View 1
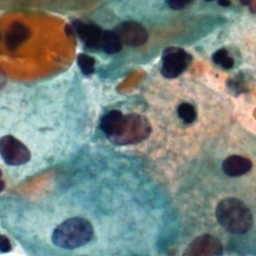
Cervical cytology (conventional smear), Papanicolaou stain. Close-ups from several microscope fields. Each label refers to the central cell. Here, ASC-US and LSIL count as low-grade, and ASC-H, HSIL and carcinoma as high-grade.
{"grade": "NILM"}
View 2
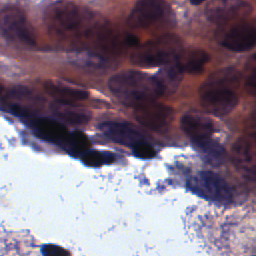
{"grade": "high-grade"}
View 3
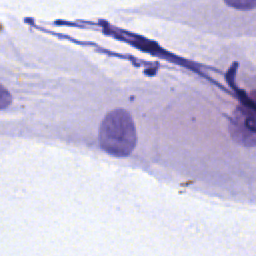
{"grade": "NILM"}
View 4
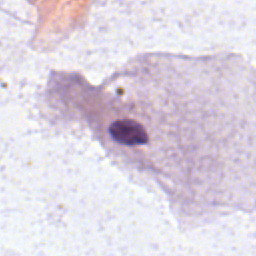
{"grade": "NILM"}
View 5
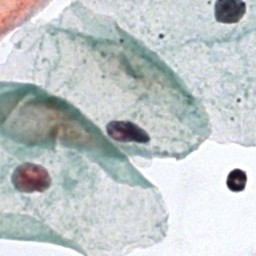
{"grade": "NILM"}
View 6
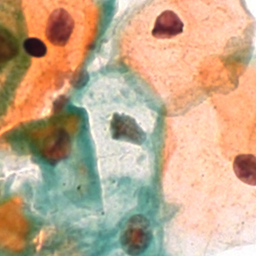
{"grade": "NILM"}
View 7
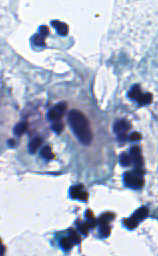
{"grade": "NILM"}
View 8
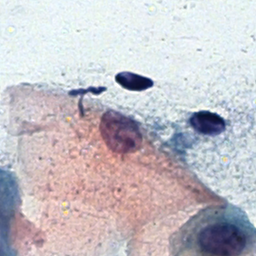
{"grade": "NILM"}